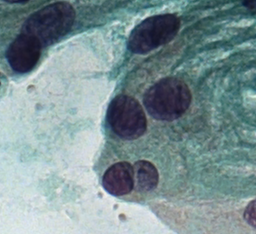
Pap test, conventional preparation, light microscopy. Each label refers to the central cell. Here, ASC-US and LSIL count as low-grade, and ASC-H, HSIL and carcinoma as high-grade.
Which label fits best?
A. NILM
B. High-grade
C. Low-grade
C. Low-grade